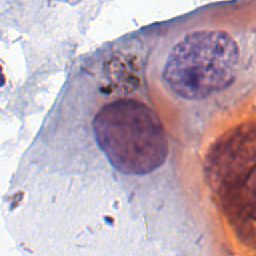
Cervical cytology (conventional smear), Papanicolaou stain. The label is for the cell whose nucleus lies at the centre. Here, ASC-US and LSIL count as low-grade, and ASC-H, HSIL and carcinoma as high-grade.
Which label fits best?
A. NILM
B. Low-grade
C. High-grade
B. Low-grade